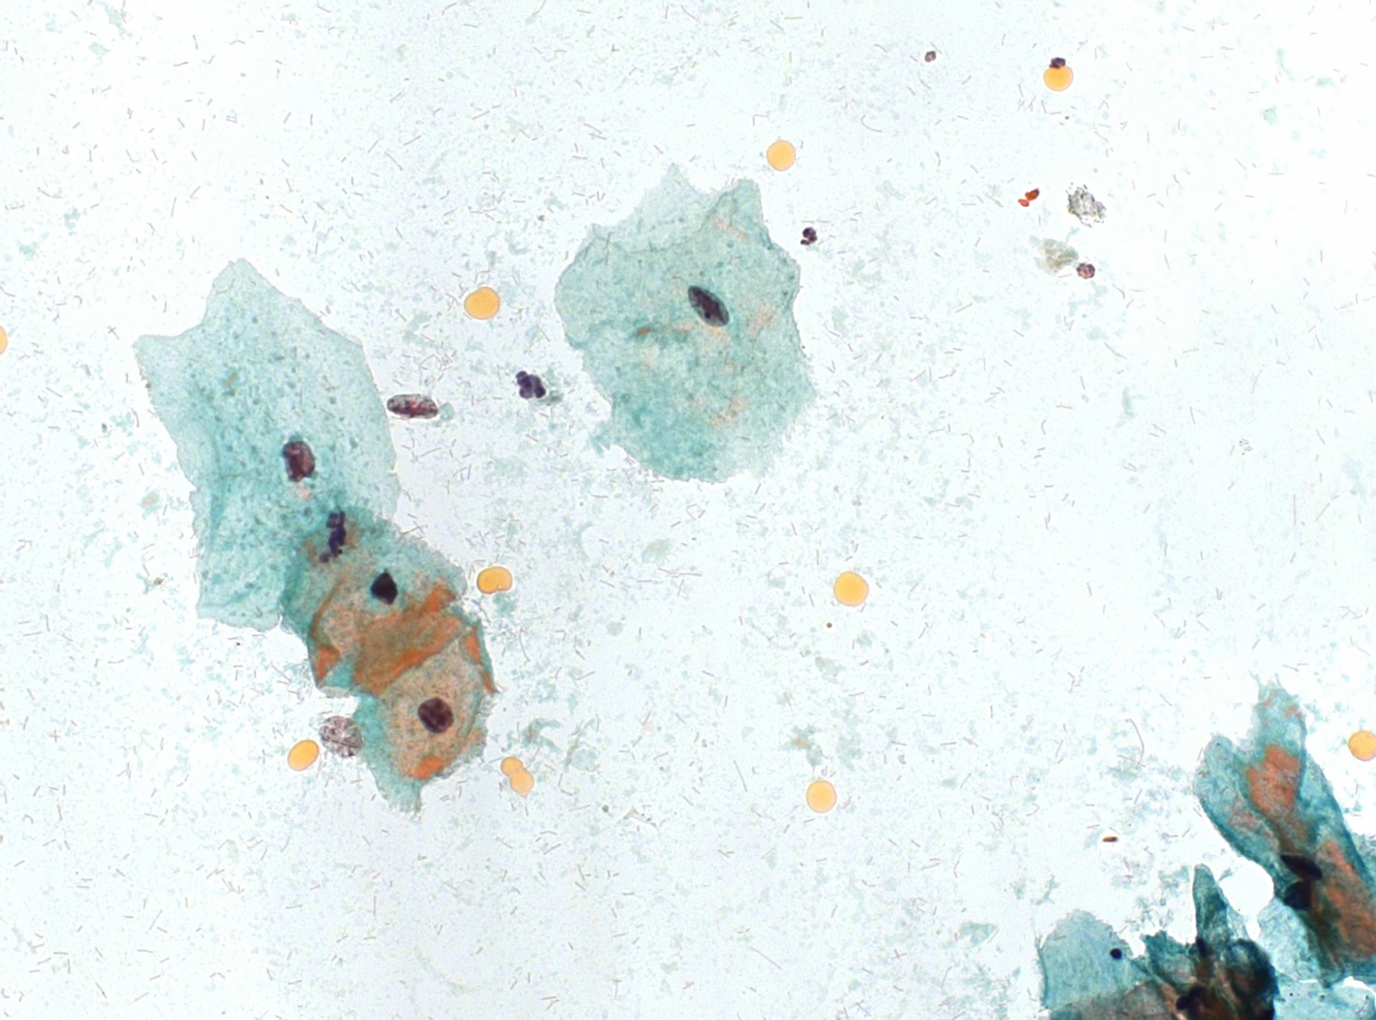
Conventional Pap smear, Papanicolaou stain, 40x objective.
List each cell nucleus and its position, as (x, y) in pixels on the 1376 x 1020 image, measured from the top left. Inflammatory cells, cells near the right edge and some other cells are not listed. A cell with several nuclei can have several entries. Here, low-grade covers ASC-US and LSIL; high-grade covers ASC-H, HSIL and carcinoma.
1. NILM: (714, 308)
2. NILM: (304, 458)
3. NILM: (387, 586)
4. NILM: (432, 715)
Listed nuclei by grade: 4 NILM.
Highest grade among these cells: negative for intraepithelial lesion or malignancy (NILM).